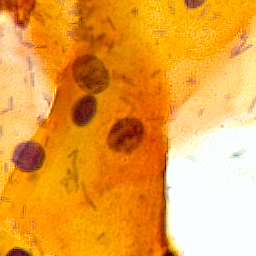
Conventional Pap smear, Papanicolaou stain, 40x objective.
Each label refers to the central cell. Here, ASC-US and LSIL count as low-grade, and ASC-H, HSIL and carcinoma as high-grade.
Read as NILM.